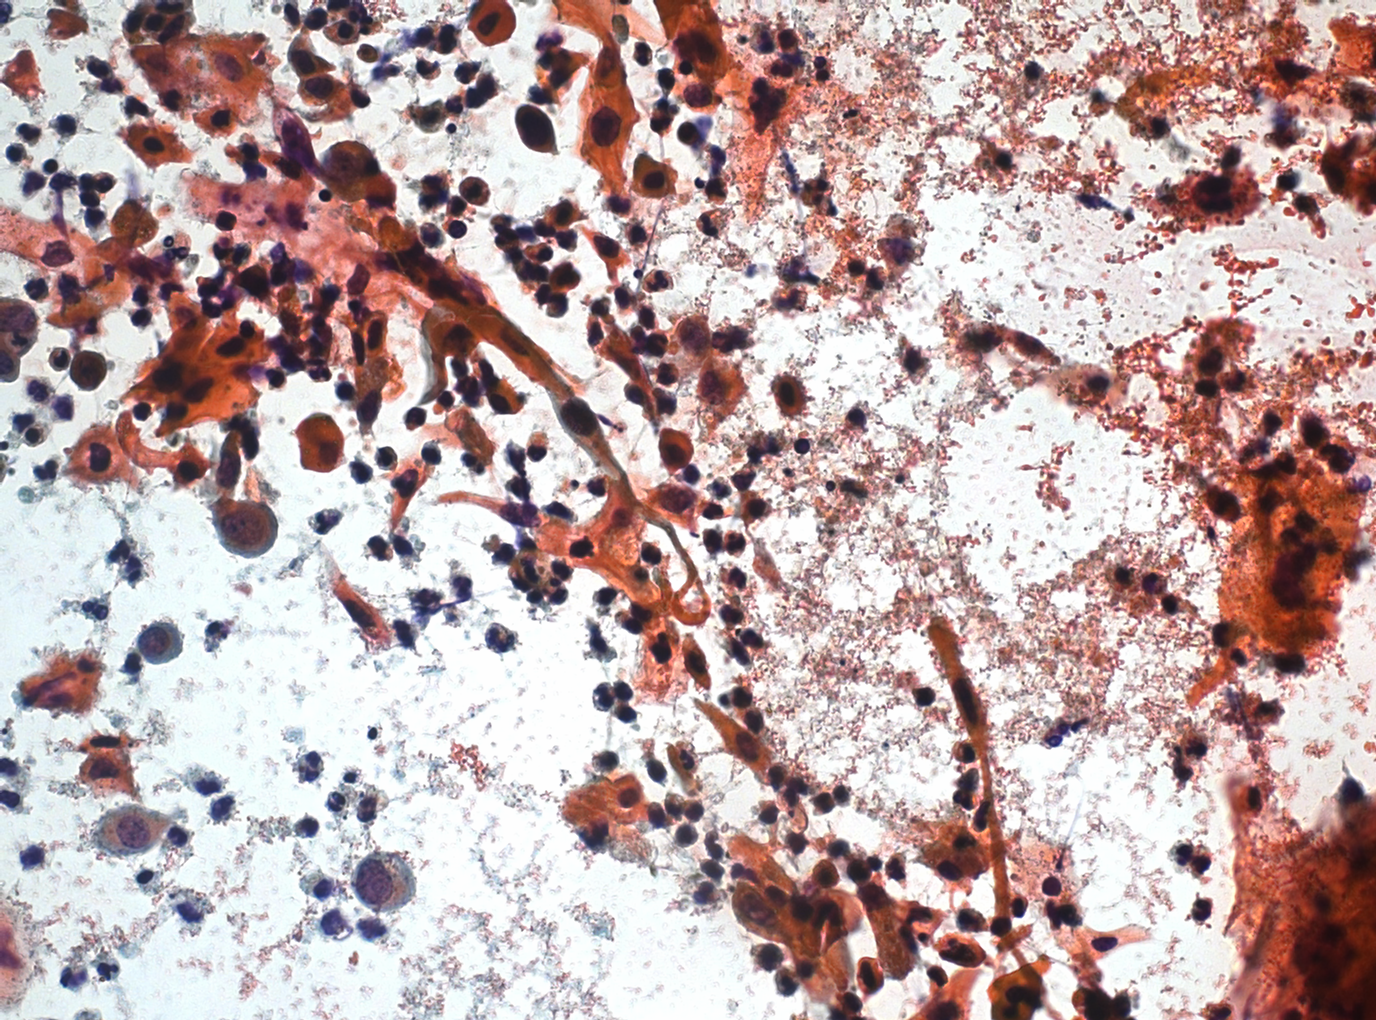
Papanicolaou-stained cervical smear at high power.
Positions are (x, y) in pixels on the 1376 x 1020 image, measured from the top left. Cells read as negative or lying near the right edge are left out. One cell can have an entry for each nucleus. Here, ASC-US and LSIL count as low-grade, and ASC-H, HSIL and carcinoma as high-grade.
High-grade at (307, 63)
High-grade at (319, 90)
High-grade at (694, 95)
Low-grade at (609, 123)
High-grade at (541, 127)
High-grade at (297, 142)
Low-grade at (1216, 194)
High-grade at (607, 246)
Low-grade at (57, 256)
Low-grade at (140, 267)
High-grade at (436, 270)
High-grade at (258, 283)
High-grade at (376, 340)
Low-grade at (233, 344)
High-grade at (520, 344)
High-grade at (360, 349)
High-grade at (91, 364)
High-grade at (91, 373)
Low-grade at (180, 380)
Low-grade at (204, 390)
High-grade at (371, 405)
High-grade at (574, 420)
Low-grade at (100, 463)
High-grade at (231, 469)
High-grade at (186, 470)
High-grade at (408, 484)
High-grade at (673, 498)
High-grade at (518, 515)
High-grade at (363, 618)
High-grade at (692, 657)
High-grade at (967, 704)
High-grade at (750, 749)
High-grade at (877, 900)
High-grade at (751, 906)
High-grade at (963, 955)
Most severe finding listed: high-grade squamous abnormality (ASC-H, HSIL or carcinoma).